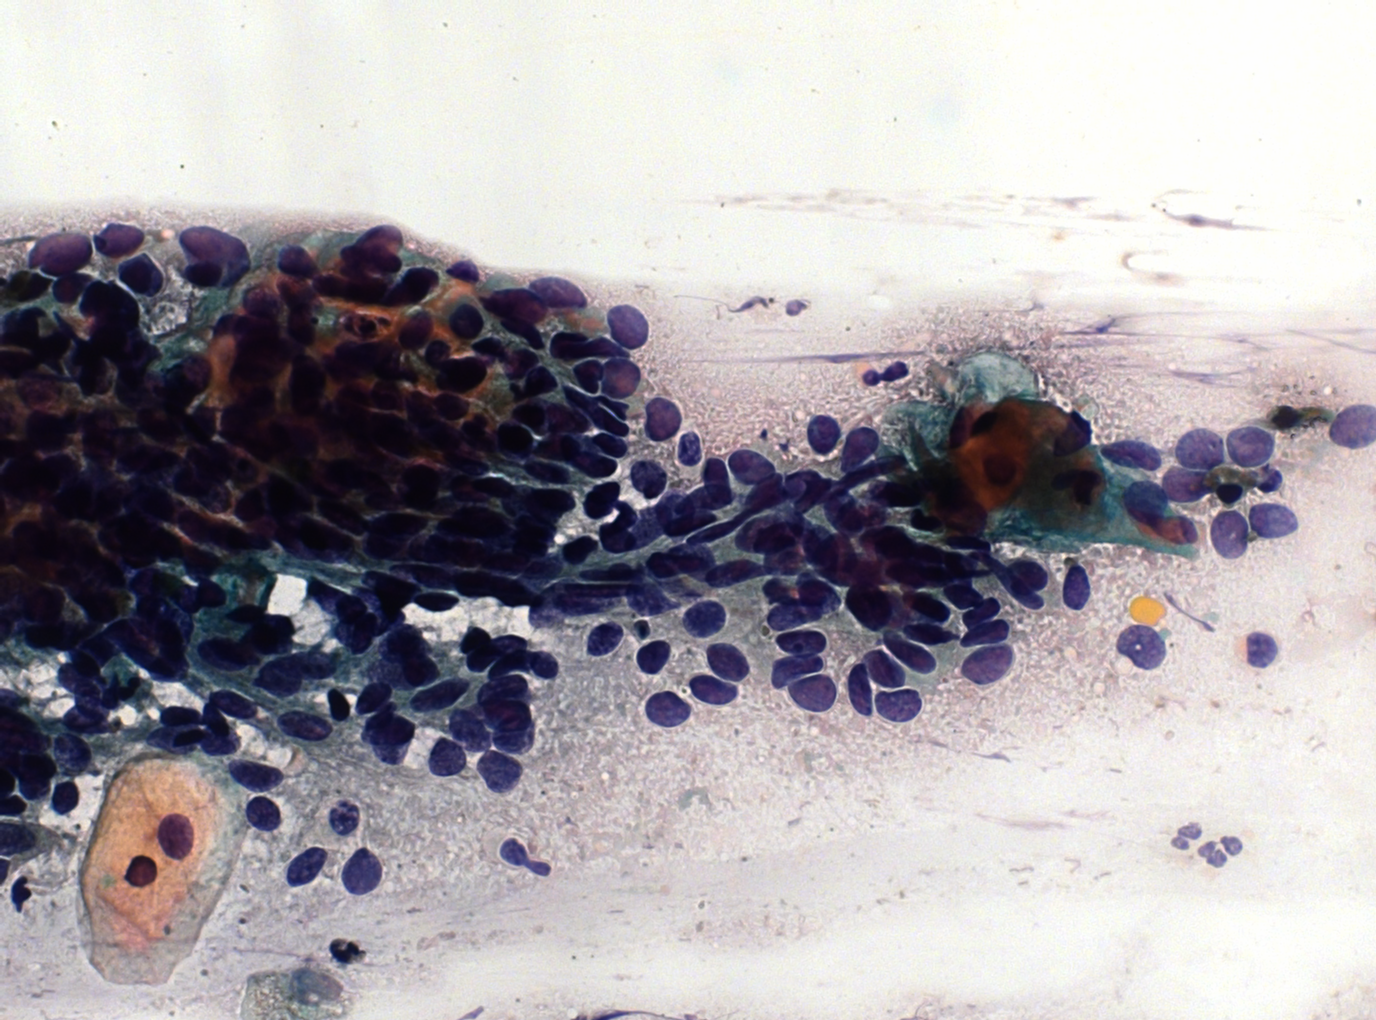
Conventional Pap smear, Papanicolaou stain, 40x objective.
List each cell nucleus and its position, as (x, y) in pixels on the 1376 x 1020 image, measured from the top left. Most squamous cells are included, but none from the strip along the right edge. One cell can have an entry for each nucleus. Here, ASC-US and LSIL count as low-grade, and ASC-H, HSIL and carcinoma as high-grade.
- (114, 240): high-grade
- (384, 240): high-grade
- (63, 251): high-grade
- (213, 251): high-grade
- (306, 260): high-grade
- (384, 264): high-grade
- (461, 267): high-grade
- (147, 273): high-grade
- (69, 279): high-grade
- (417, 287): high-grade
- (551, 293): high-grade
- (525, 305): high-grade
- (467, 320): high-grade
- (635, 321): high-grade
- (303, 325): high-grade
- (515, 326): high-grade
- (566, 339): high-grade
- (602, 345): high-grade
- (465, 369): high-grade
- (585, 374): high-grade
- (623, 374): high-grade
- (317, 385): high-grade
- (561, 411): high-grade
- (597, 416): high-grade
- (959, 425): high-grade
- (656, 427): high-grade
- (825, 428): high-grade
- (1073, 437): high-grade
- (514, 440): high-grade
- (695, 442): high-grade
- (557, 444): high-grade
- (609, 444): high-grade
- (863, 445): high-grade
- (1203, 446): high-grade
- (1142, 448): high-grade
- (923, 452): high-grade
- (587, 462): high-grade
- (750, 466): high-grade
- (873, 466): high-grade
- (717, 476): high-grade
- (651, 484): high-grade
- (807, 485): high-grade
- (416, 487): high-grade
- (1184, 488): high-grade
- (216, 494): high-grade
- (699, 496): high-grade
- (295, 500): high-grade
- (602, 500): high-grade
- (1146, 503): high-grade
- (479, 514): high-grade
- (693, 521): high-grade
- (929, 521): high-grade
- (198, 526): high-grade
- (720, 530): high-grade
- (1230, 532): high-grade
- (322, 533): high-grade
- (579, 554): high-grade
- (828, 554): high-grade
- (663, 562): high-grade
- (678, 563): high-grade
- (431, 568): high-grade
- (615, 568): high-grade
- (717, 571): high-grade
- (1031, 577): high-grade
- (393, 580): high-grade
- (180, 586): high-grade
- (596, 587): high-grade
- (1019, 589): high-grade
- (1070, 589): high-grade
- (818, 592): high-grade
- (927, 592): high-grade
- (341, 596): high-grade
- (963, 596): high-grade
- (437, 604): high-grade
- (866, 604): high-grade
- (99, 609): high-grade
- (975, 613): high-grade
- (704, 614): high-grade
- (249, 616): high-grade
- (785, 616): high-grade
- (921, 629): high-grade
- (983, 632): high-grade
- (795, 634): high-grade
- (599, 641): high-grade
- (912, 646): high-grade
- (485, 647): high-grade
- (510, 647): high-grade
- (653, 649): high-grade
- (1149, 650): high-grade
- (227, 655): high-grade
- (545, 655): high-grade
- (728, 659): high-grade
- (797, 661): high-grade
- (999, 661): high-grade
- (314, 662): high-grade
- (393, 664): high-grade
- (882, 668): high-grade
- (281, 670): high-grade
- (77, 677): high-grade
- (816, 686): high-grade
- (512, 689): high-grade
- (863, 689): high-grade
- (708, 692): high-grade
- (441, 695): high-grade
- (377, 697): high-grade
- (903, 697): high-grade
- (230, 703): high-grade
- (665, 707): high-grade
- (213, 716): high-grade
- (81, 719): high-grade
- (308, 725): high-grade
- (390, 733): high-grade
- (179, 737): high-grade
- (218, 739): high-grade
- (78, 752): high-grade
- (458, 758): high-grade
- (512, 773): high-grade
- (263, 775): high-grade
- (180, 829): NILM
- (312, 866): high-grade
- (147, 871): NILM
- (380, 877): high-grade
Highest grade among these cells: high-grade (ASC-H or worse).